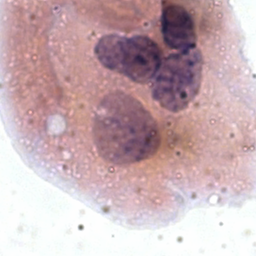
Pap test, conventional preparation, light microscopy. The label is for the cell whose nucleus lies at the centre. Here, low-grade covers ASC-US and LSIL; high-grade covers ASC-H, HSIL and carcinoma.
{"grade": "low-grade"}